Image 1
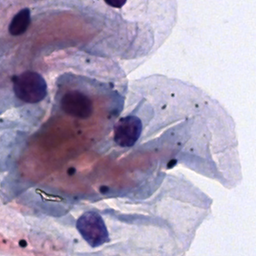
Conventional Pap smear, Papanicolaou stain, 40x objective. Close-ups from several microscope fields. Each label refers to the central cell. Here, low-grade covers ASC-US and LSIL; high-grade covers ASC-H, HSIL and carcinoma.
Grade: NILM
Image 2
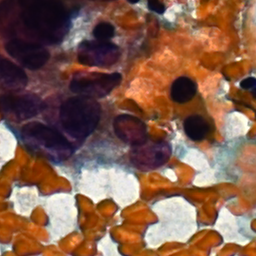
Grade: high-grade (ASC-H or worse)
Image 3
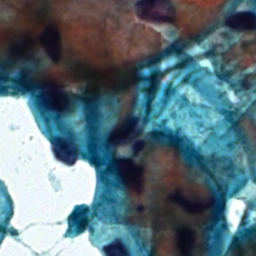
Grade: NILM
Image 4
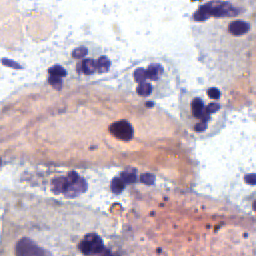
Grade: NILM